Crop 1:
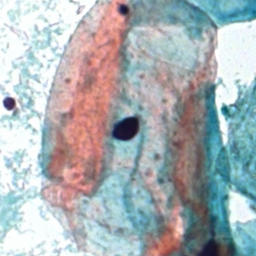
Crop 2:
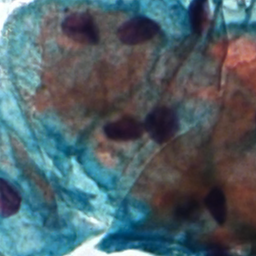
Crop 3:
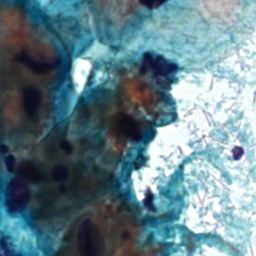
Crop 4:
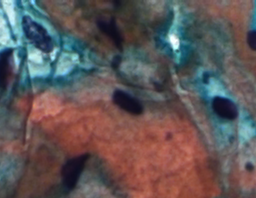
Conventional Pap smear, Papanicolaou stain, 40x objective.
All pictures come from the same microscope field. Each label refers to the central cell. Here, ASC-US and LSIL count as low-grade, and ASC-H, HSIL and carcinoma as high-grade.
Crop 1: negative (NILM)
Crop 2: negative (NILM)
Crop 3: negative (NILM)
Crop 4: negative (NILM)